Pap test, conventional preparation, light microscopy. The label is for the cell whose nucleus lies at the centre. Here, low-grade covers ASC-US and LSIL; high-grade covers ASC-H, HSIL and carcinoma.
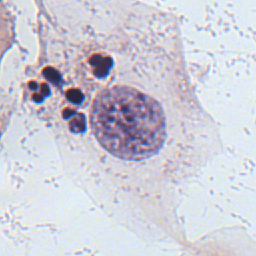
Seen here: low-grade.